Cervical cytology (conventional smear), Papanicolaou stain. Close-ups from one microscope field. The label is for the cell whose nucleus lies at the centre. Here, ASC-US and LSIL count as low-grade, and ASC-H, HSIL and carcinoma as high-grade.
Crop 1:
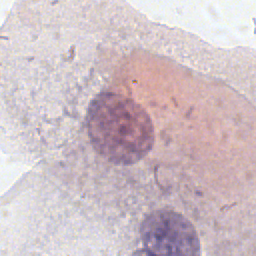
Atypical or low-grade squamous change (ASC-US or LSIL).
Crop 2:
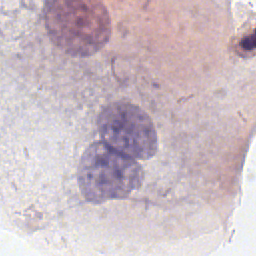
Interpretation: atypical or low-grade squamous change (ASC-US or LSIL).